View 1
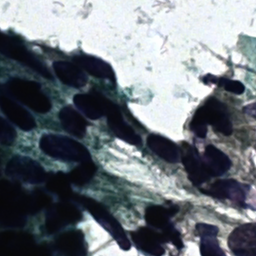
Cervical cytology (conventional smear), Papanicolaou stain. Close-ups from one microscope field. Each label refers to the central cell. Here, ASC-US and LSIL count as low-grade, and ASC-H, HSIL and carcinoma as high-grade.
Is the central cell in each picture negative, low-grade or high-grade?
Seen here: high-grade squamous abnormality (ASC-H, HSIL or carcinoma).
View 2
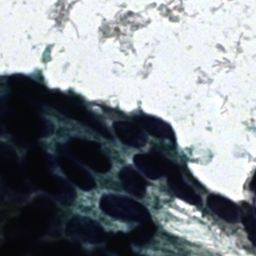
Read as high-grade squamous abnormality (ASC-H, HSIL or carcinoma).